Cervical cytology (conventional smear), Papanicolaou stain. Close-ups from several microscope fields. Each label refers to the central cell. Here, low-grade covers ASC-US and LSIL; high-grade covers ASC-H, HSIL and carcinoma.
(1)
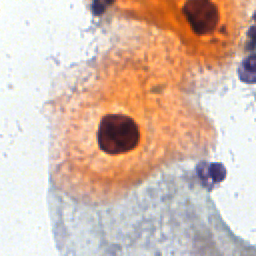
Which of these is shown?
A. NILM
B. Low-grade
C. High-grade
B. Low-grade
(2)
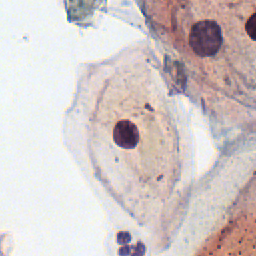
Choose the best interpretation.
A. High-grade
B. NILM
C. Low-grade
B. NILM
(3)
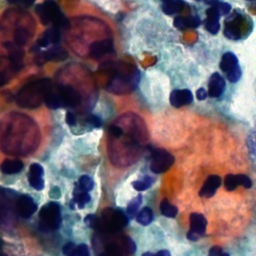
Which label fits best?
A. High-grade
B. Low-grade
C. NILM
A. High-grade